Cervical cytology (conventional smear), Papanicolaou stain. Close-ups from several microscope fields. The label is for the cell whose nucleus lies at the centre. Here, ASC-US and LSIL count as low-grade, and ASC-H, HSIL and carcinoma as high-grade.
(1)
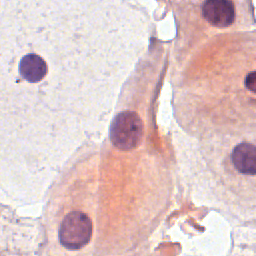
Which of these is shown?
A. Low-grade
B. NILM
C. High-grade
B. NILM
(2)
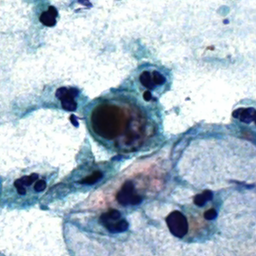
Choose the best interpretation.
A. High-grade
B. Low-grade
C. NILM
A. High-grade
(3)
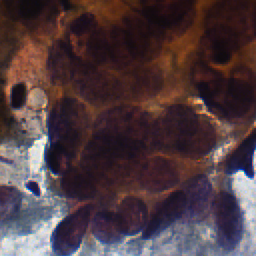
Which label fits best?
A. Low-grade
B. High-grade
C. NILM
B. High-grade